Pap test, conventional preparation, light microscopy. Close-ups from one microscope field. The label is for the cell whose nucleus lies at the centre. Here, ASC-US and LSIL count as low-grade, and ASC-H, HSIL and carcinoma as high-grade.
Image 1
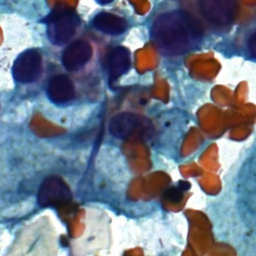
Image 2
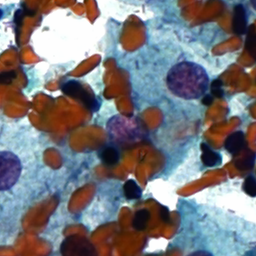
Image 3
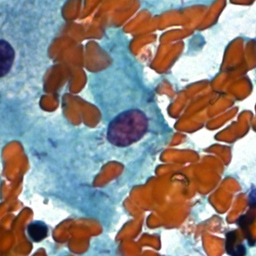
Image 1: NILM
Image 2: NILM
Image 3: NILM